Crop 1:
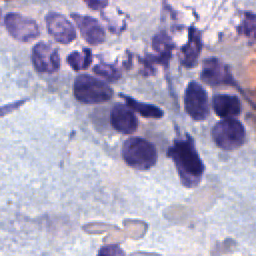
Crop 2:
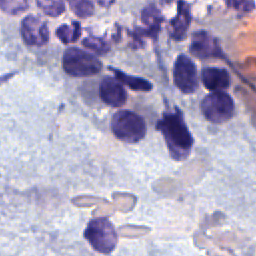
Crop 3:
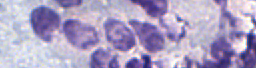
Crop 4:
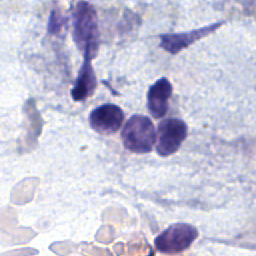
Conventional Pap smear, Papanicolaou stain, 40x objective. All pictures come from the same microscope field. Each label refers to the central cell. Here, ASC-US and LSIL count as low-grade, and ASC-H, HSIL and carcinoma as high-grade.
Crop 1: NILM
Crop 2: NILM
Crop 3: NILM
Crop 4: NILM